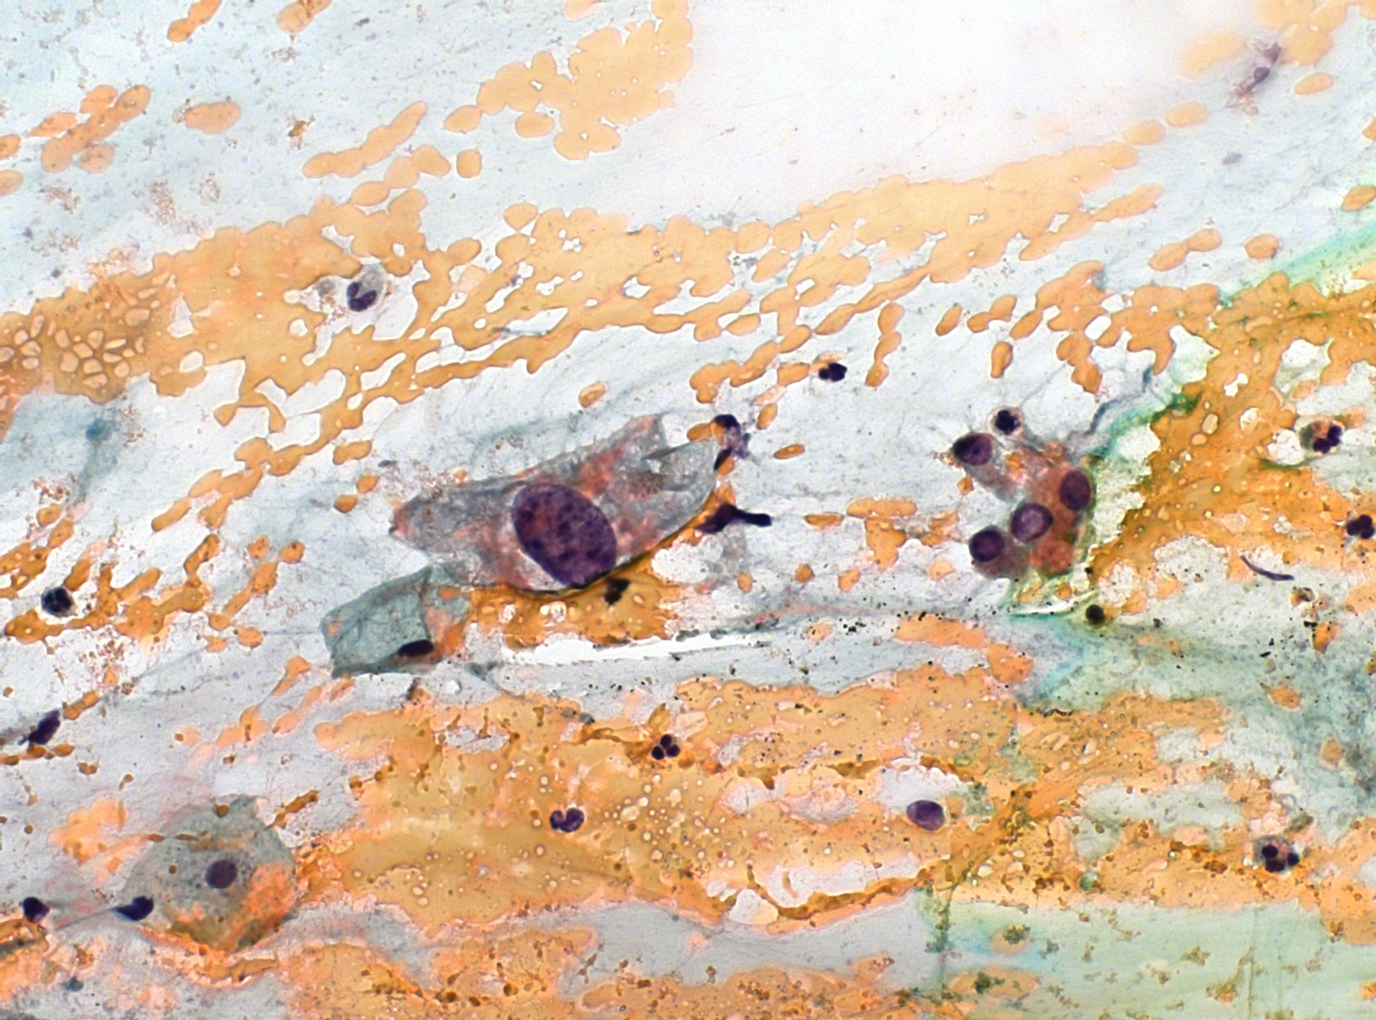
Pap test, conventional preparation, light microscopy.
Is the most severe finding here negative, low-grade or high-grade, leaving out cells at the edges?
Atypical or low-grade squamous change (ASC-US or LSIL).
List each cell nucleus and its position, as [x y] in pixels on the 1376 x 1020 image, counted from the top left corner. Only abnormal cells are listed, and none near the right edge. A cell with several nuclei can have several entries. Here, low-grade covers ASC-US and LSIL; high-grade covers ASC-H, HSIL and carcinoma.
Low-grade range, ASC-US to LSIL at [567 535]